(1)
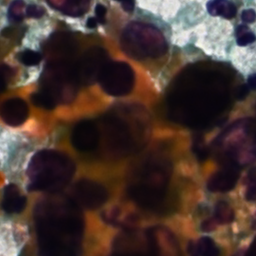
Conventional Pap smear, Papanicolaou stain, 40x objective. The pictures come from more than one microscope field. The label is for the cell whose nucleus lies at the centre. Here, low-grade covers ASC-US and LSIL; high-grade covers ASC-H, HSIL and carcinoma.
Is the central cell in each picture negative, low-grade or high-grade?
Read as high-grade (ASC-H or worse).
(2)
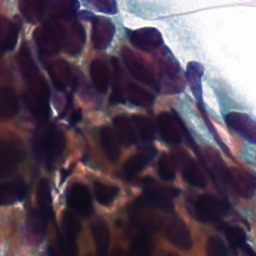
Read as high-grade (ASC-H or worse).
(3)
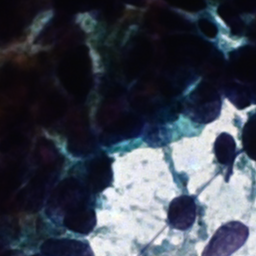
Classified as high-grade (ASC-H or worse).
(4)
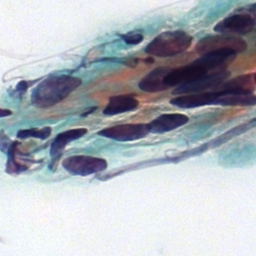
High-grade (ASC-H or worse).
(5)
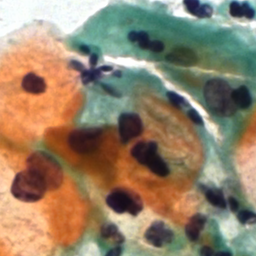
Read as NILM.
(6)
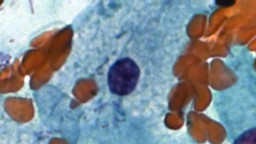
Interpretation: NILM.